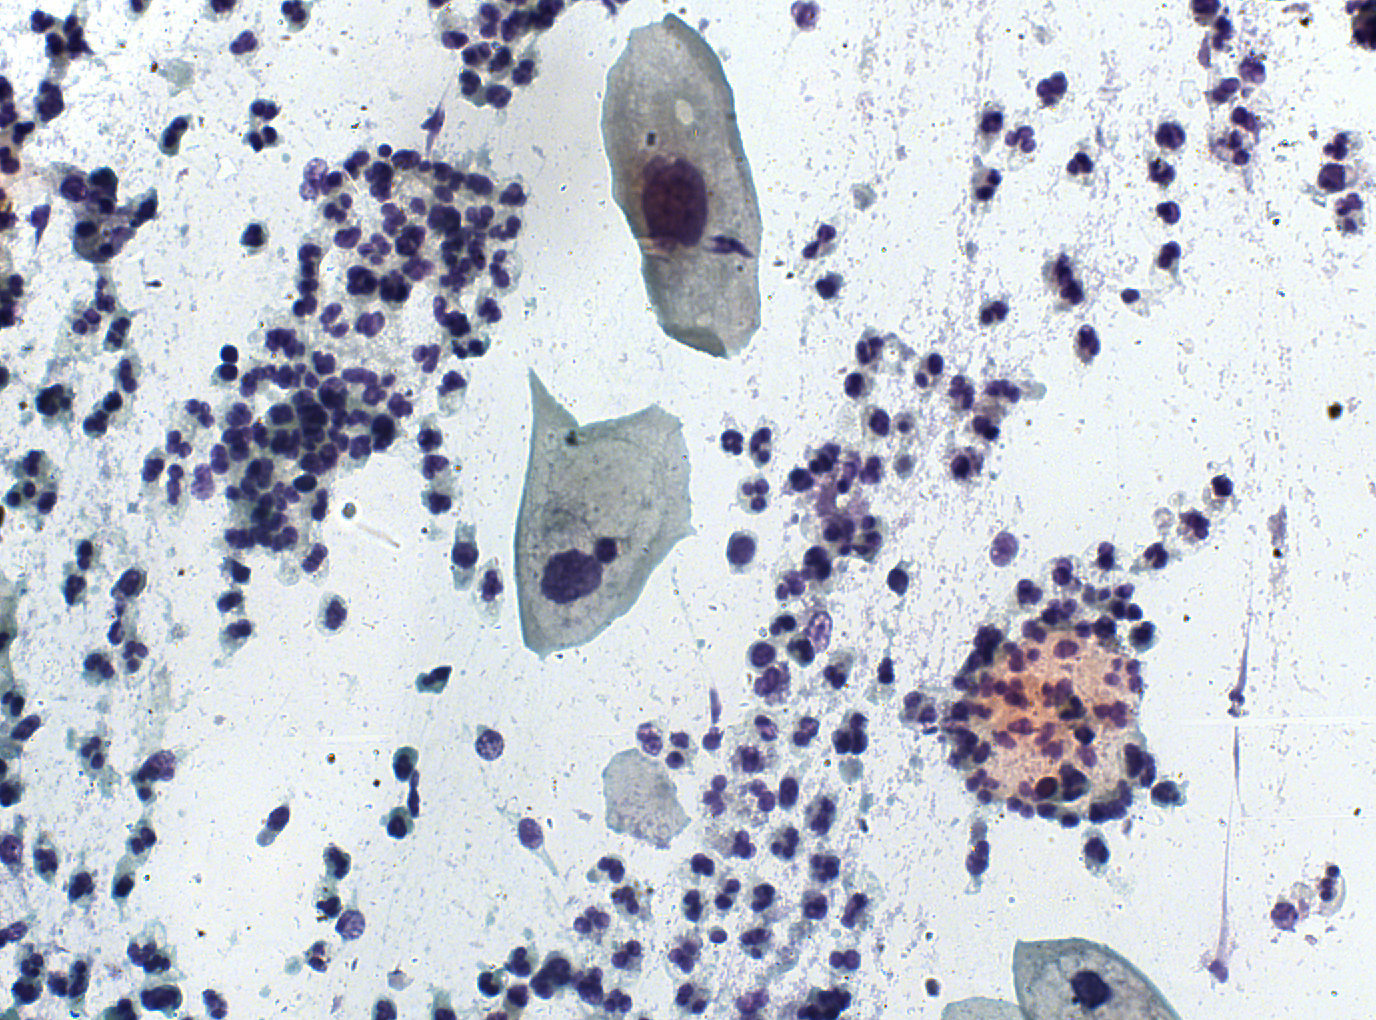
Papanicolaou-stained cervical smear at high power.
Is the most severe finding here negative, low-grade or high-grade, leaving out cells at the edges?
Low-grade (ASC-US or LSIL).
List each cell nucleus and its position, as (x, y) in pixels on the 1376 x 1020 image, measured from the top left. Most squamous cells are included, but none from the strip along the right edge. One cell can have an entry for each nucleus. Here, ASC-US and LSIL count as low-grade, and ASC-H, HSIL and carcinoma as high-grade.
Low-grade range, ASC-US to LSIL: (677, 203); (575, 569)
Negative (NILM): (1083, 989)
Listed nuclei by grade: 2 low-grade and 1 NILM.